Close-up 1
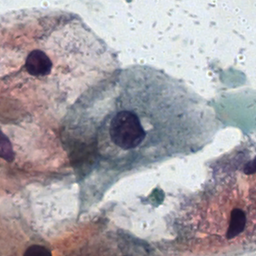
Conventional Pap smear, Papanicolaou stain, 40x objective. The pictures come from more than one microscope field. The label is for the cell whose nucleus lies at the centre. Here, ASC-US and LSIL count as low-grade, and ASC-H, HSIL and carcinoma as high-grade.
Seen here: low-grade (ASC-US or LSIL).
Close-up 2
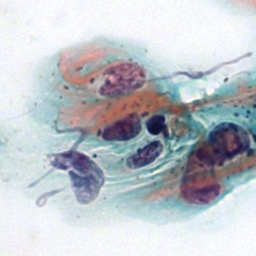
Classified as high-grade range, ASC-H to squamous cell carcinoma.
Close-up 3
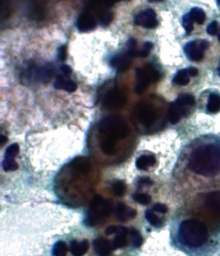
Classified as high-grade range, ASC-H to squamous cell carcinoma.
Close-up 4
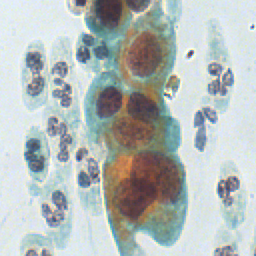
Read as high-grade range, ASC-H to squamous cell carcinoma.
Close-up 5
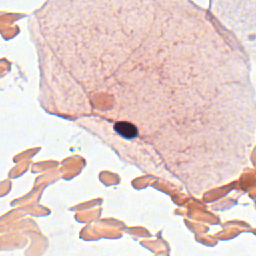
Interpretation: negative for intraepithelial lesion or malignancy (NILM).
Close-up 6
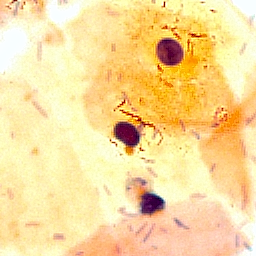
Classified as negative for intraepithelial lesion or malignancy (NILM).
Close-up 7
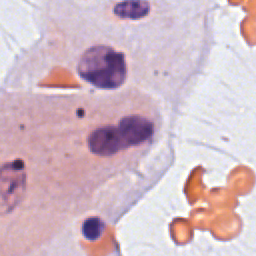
Interpretation: negative for intraepithelial lesion or malignancy (NILM).
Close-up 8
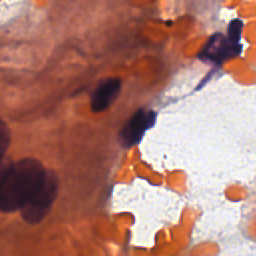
Interpretation: negative for intraepithelial lesion or malignancy (NILM).